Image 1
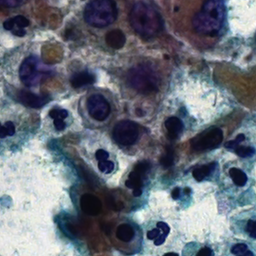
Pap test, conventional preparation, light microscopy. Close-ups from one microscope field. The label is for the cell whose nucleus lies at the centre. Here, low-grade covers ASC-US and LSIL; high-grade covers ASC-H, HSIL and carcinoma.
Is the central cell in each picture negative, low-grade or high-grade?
Read as high-grade squamous abnormality (ASC-H, HSIL or carcinoma).
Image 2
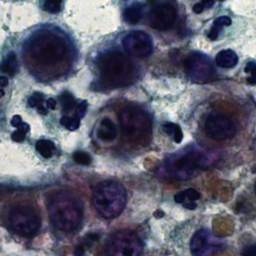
High-grade squamous abnormality (ASC-H, HSIL or carcinoma).
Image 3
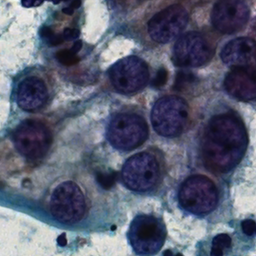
Read as high-grade squamous abnormality (ASC-H, HSIL or carcinoma).
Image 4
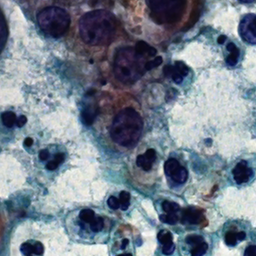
Read as high-grade squamous abnormality (ASC-H, HSIL or carcinoma).